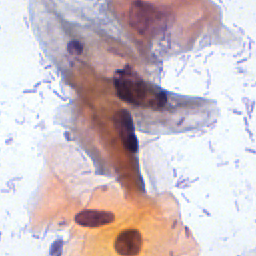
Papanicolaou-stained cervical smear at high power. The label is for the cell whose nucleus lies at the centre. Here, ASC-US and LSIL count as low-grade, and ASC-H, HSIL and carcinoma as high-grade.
{"grade": "low-grade"}